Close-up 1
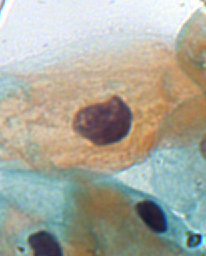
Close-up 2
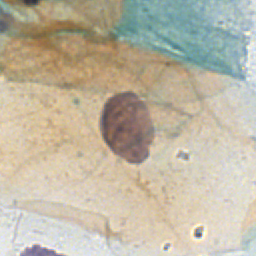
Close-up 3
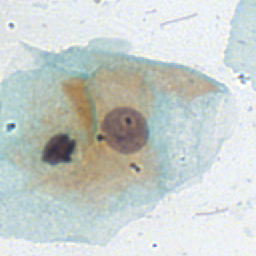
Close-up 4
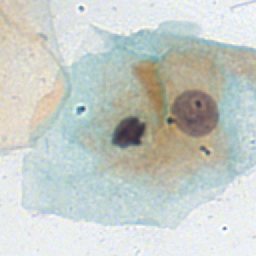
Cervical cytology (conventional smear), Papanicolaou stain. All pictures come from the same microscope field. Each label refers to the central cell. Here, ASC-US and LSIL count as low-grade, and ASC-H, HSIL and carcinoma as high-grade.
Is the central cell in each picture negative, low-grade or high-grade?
Close-up 1: NILM
Close-up 2: low-grade (ASC-US or LSIL)
Close-up 3: NILM
Close-up 4: NILM